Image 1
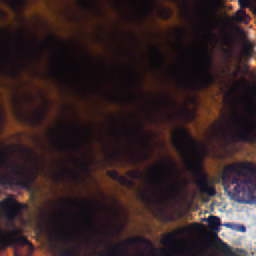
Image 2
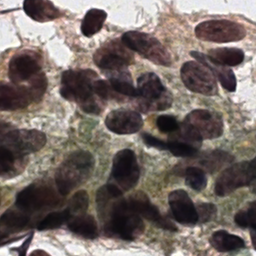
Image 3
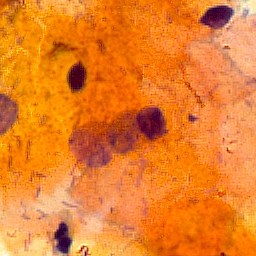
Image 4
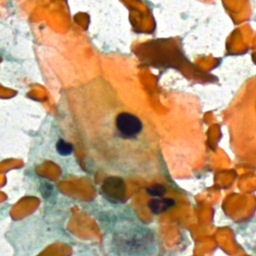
Conventional Pap smear, Papanicolaou stain, 40x objective.
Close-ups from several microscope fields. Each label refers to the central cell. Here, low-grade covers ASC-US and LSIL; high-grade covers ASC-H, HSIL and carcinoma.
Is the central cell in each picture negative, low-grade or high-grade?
Image 1: high-grade range, ASC-H to squamous cell carcinoma
Image 2: high-grade range, ASC-H to squamous cell carcinoma
Image 3: NILM
Image 4: NILM